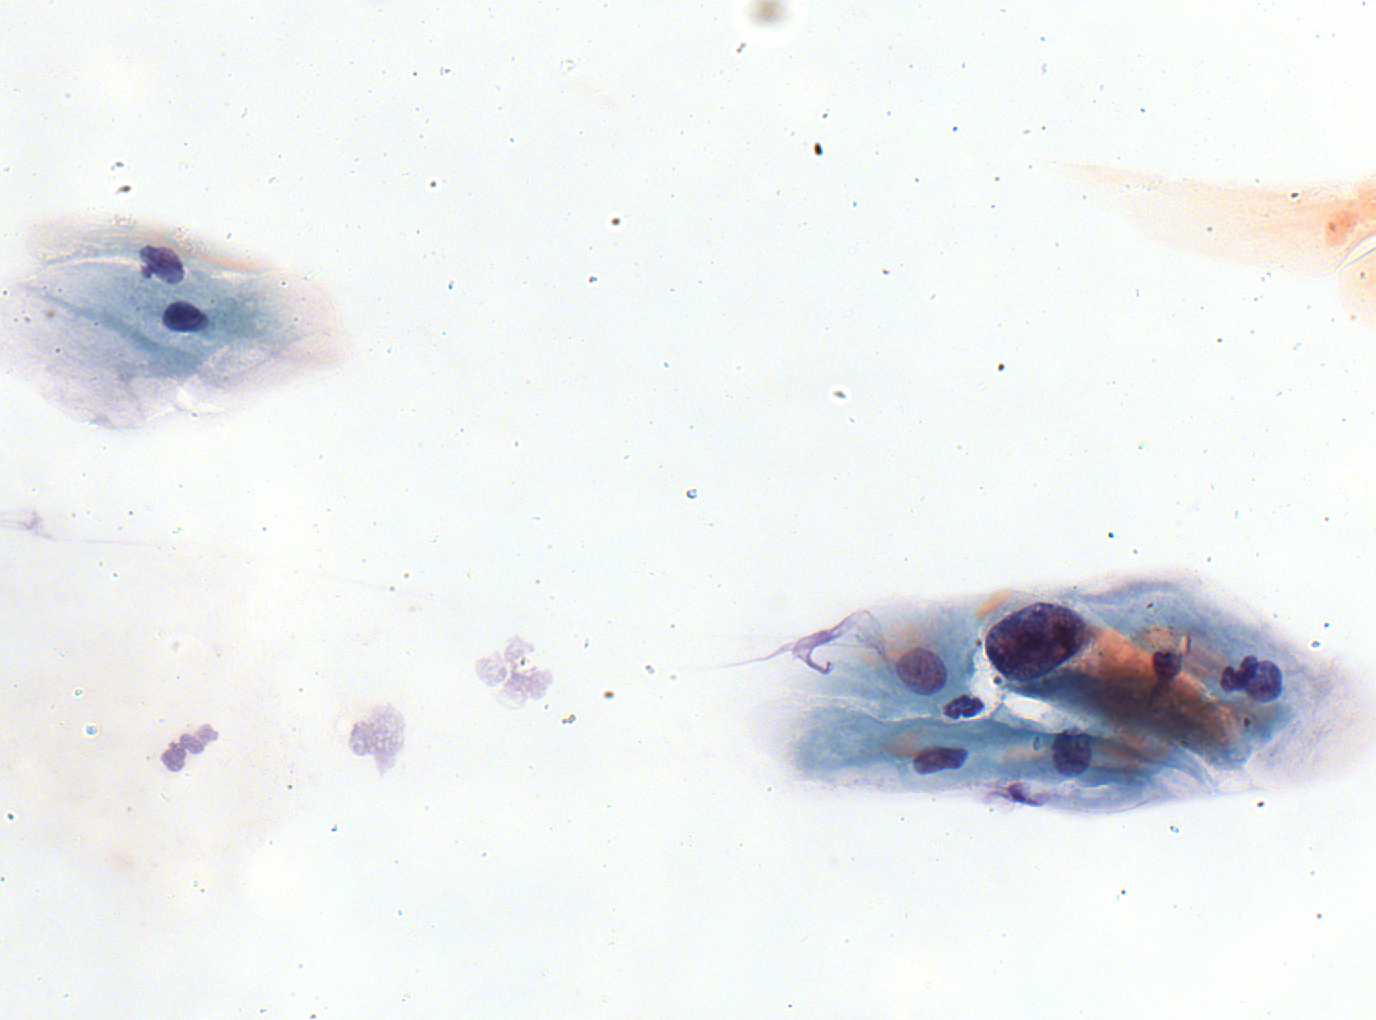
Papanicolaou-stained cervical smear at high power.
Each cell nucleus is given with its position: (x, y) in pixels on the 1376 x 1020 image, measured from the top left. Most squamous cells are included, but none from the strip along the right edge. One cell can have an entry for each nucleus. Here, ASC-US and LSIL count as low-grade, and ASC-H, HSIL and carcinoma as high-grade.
NILM at (162, 265)
NILM at (173, 310)
Low-grade at (1042, 638)
NILM at (1163, 665)
NILM at (924, 675)
NILM at (1258, 678)
NILM at (1074, 737)
NILM at (952, 755)
Listed nuclei by grade: 7 NILM and 1 low-grade.
Highest grade among these cells: low-grade range, ASC-US to LSIL.